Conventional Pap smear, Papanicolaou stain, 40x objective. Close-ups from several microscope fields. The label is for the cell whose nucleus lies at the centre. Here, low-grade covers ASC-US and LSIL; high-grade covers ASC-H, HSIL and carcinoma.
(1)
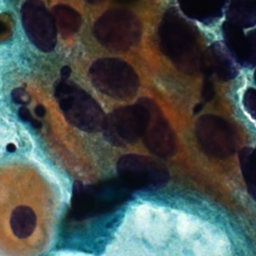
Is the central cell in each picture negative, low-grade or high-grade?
Read as high-grade squamous abnormality (ASC-H, HSIL or carcinoma).
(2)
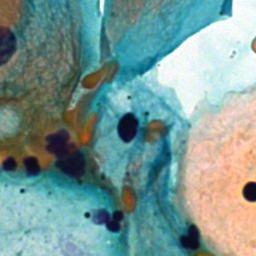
Read as NILM.
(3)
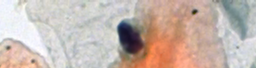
Classified as NILM.
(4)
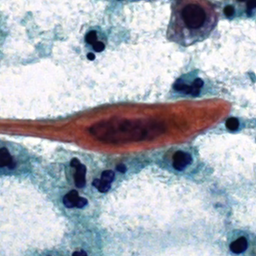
High-grade squamous abnormality (ASC-H, HSIL or carcinoma).